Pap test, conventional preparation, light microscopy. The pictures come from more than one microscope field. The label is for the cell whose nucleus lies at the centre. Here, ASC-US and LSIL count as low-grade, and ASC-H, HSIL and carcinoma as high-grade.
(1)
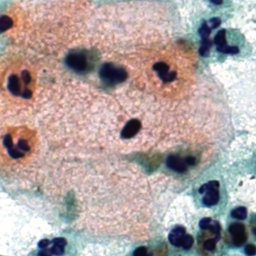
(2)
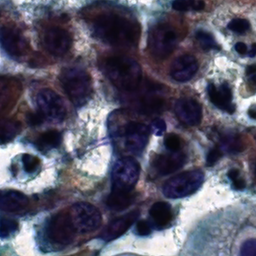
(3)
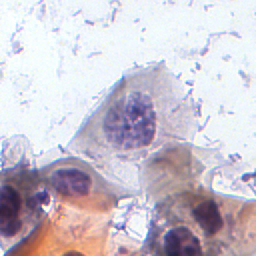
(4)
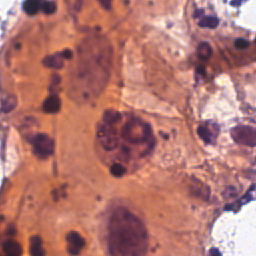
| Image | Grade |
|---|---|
| 1 | negative (NILM) |
| 2 | high-grade squamous abnormality (ASC-H, HSIL or carcinoma) |
| 3 | low-grade (ASC-US or LSIL) |
| 4 | low-grade (ASC-US or LSIL) |